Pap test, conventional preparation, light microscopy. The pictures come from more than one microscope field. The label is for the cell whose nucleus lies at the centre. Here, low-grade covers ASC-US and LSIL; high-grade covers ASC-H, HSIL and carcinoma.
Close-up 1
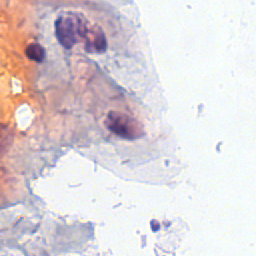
Read as NILM.
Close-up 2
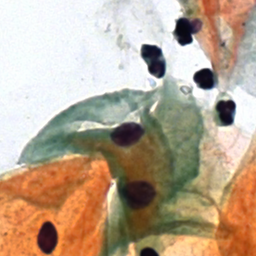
Seen here: NILM.
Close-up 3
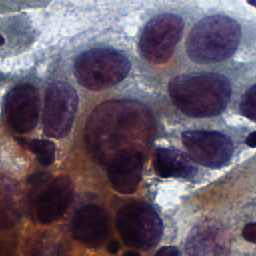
High-grade.
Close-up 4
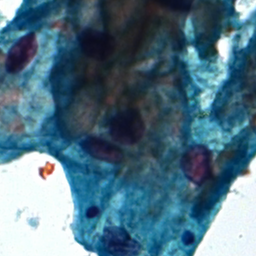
Classified as NILM.
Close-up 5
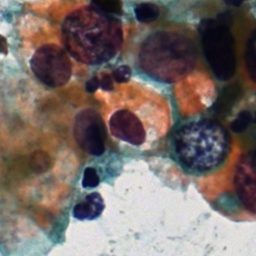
Interpretation: high-grade.